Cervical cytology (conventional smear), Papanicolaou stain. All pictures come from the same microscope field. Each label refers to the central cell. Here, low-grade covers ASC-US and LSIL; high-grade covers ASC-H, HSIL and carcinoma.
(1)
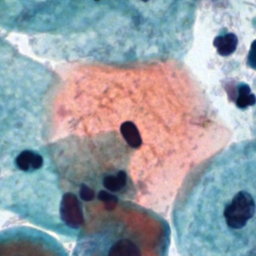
Seen here: NILM.
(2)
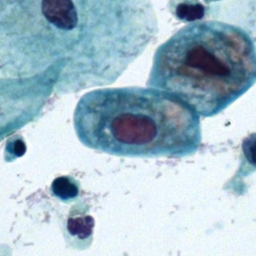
Read as NILM.